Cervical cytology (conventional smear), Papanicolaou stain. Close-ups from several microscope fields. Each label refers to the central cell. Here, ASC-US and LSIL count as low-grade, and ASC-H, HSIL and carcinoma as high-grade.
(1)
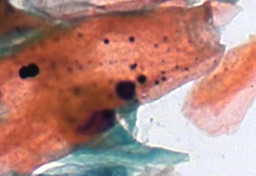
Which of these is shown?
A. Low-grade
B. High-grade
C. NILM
C. NILM
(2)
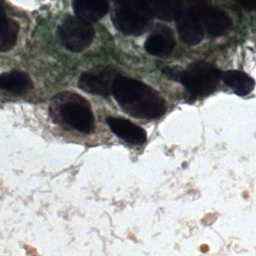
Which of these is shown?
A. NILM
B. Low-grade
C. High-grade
C. High-grade
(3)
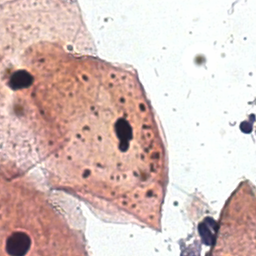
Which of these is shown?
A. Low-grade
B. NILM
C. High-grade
B. NILM